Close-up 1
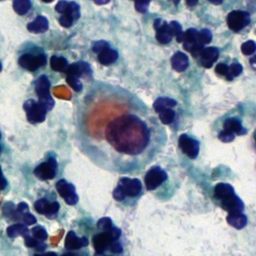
Conventional Pap smear, Papanicolaou stain, 40x objective.
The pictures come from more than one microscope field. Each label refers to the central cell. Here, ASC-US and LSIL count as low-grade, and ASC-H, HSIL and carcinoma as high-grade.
Negative for intraepithelial lesion or malignancy (NILM).
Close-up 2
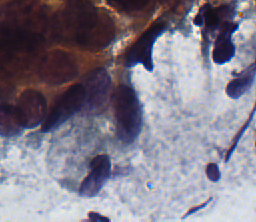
Classified as high-grade squamous abnormality (ASC-H, HSIL or carcinoma).